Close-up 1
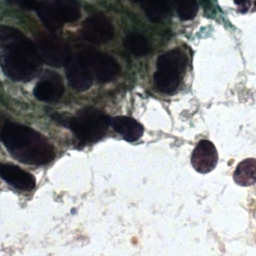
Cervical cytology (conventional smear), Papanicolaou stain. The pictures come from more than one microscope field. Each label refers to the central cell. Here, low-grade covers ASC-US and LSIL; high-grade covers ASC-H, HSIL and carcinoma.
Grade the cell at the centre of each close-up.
Classified as high-grade.
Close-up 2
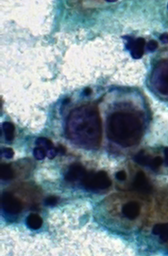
Interpretation: high-grade.
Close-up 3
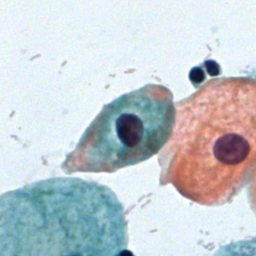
Seen here: NILM.
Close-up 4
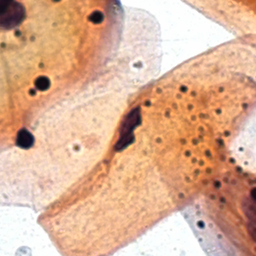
Read as low-grade.
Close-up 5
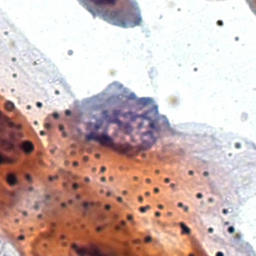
Classified as low-grade.